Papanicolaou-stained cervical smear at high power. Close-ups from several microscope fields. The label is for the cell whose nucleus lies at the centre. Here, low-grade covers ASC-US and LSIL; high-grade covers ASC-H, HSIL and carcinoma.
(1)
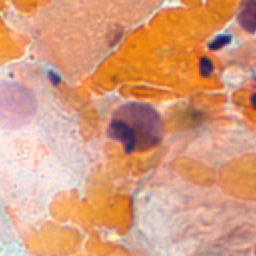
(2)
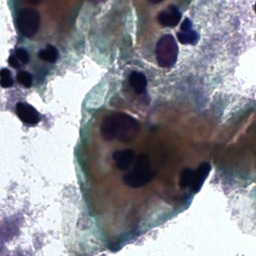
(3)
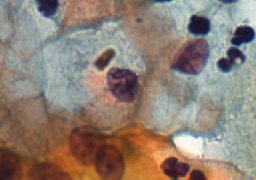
Image 1: negative (NILM)
Image 2: negative (NILM)
Image 3: negative (NILM)